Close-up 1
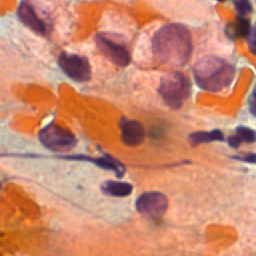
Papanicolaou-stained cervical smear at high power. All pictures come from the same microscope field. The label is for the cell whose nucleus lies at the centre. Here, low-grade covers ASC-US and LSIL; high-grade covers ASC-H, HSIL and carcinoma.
Negative (NILM).
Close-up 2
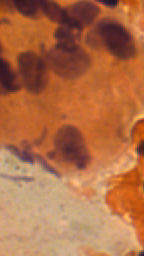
Negative (NILM).
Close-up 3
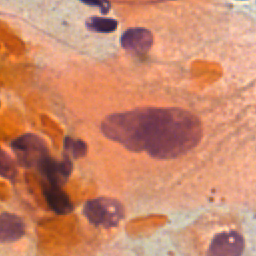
Classified as atypical or low-grade squamous change (ASC-US or LSIL).
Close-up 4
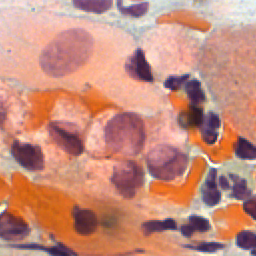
Negative (NILM).
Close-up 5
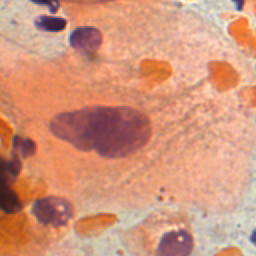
Interpretation: atypical or low-grade squamous change (ASC-US or LSIL).